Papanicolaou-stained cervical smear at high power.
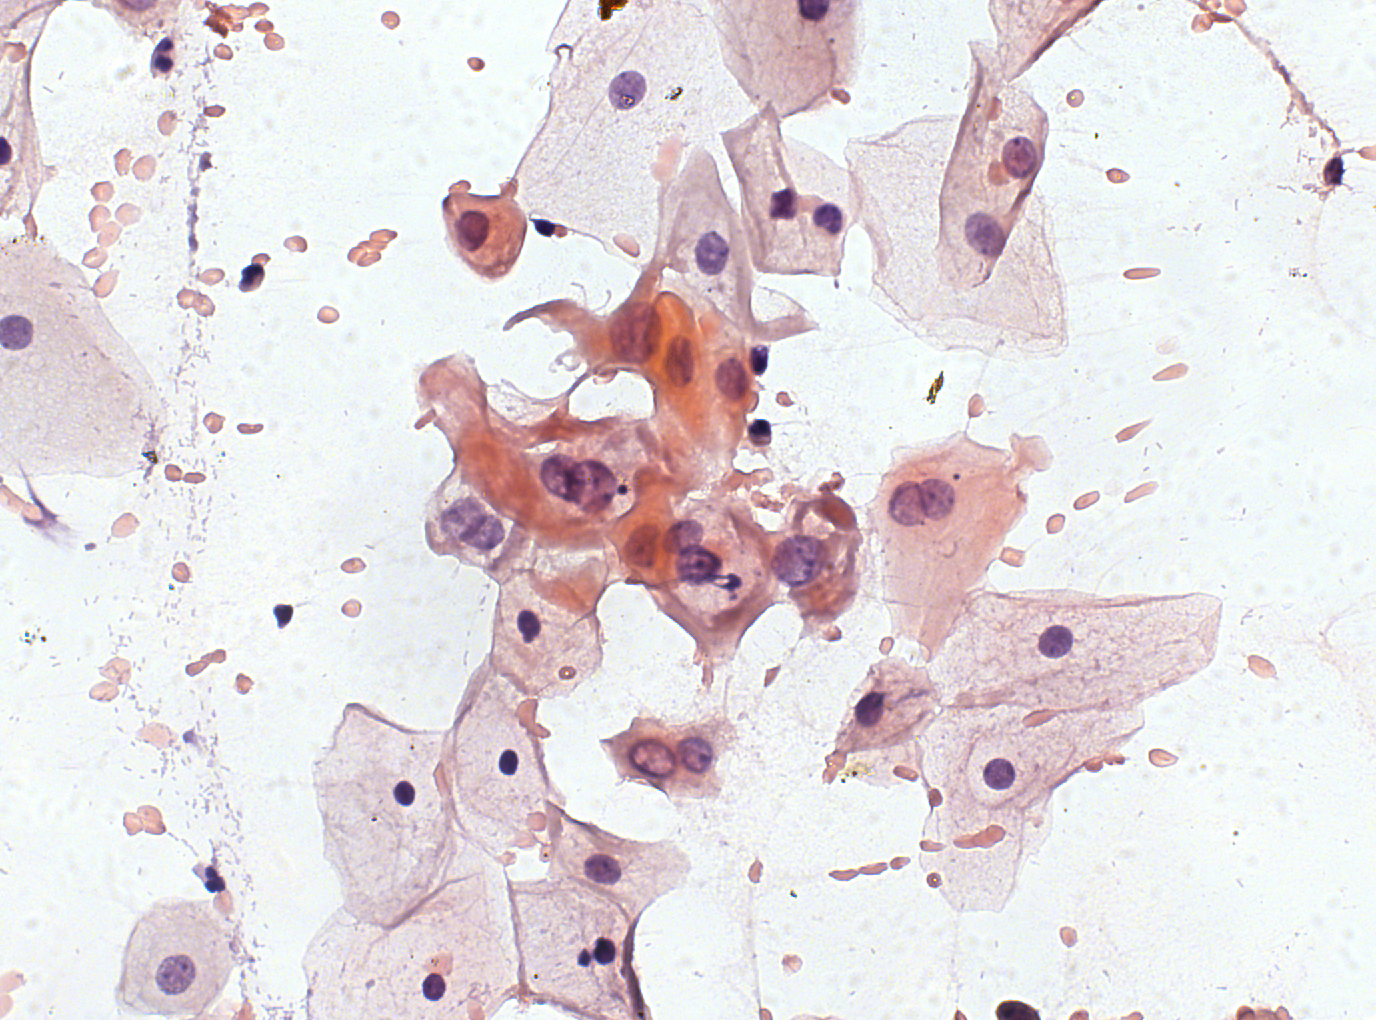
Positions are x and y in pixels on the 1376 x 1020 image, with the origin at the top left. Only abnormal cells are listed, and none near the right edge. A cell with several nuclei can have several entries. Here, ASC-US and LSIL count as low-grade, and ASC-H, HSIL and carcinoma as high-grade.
- x=630, y=330: low-grade
- x=677, y=354: low-grade
- x=732, y=377: low-grade
- x=564, y=475: low-grade
- x=593, y=484: low-grade
- x=942, y=490: low-grade
- x=909, y=494: low-grade
- x=462, y=516: low-grade
- x=483, y=532: low-grade
- x=682, y=532: low-grade
- x=634, y=538: low-grade
- x=801, y=558: low-grade
- x=704, y=563: low-grade
- x=998, y=776: low-grade
Most severe finding listed: atypical or low-grade squamous change (ASC-US or LSIL).